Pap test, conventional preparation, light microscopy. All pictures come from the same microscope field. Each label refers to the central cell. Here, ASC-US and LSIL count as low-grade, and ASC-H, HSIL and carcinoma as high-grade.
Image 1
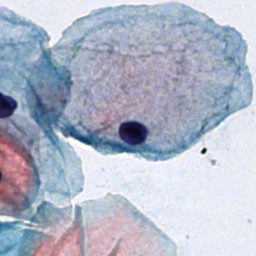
Seen here: negative (NILM).
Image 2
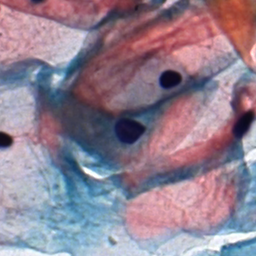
Read as negative (NILM).
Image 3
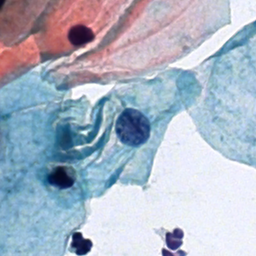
Interpretation: negative (NILM).